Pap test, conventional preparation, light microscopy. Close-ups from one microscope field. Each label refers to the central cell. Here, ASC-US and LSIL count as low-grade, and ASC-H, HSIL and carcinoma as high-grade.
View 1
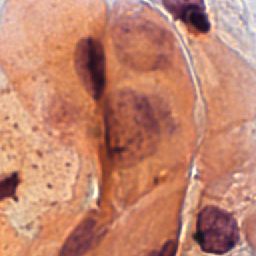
Read as low-grade (ASC-US or LSIL).
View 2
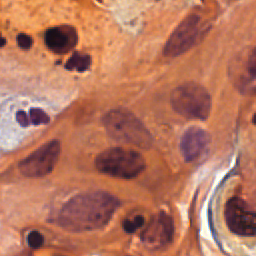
Low-grade (ASC-US or LSIL).
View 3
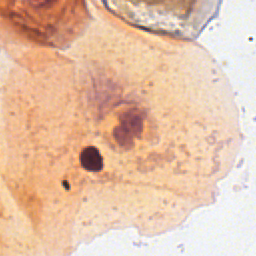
Negative for intraepithelial lesion or malignancy (NILM).
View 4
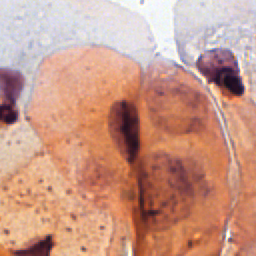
Classified as low-grade (ASC-US or LSIL).
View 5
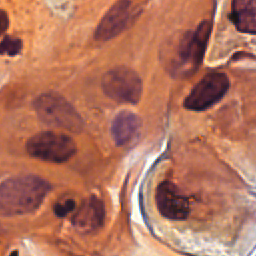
Read as low-grade (ASC-US or LSIL).
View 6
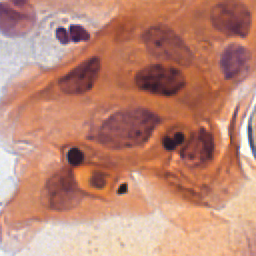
Low-grade (ASC-US or LSIL).